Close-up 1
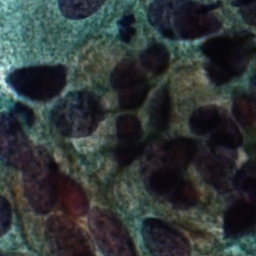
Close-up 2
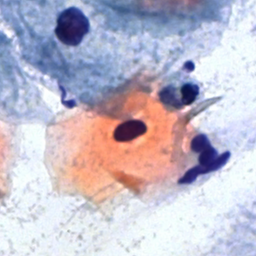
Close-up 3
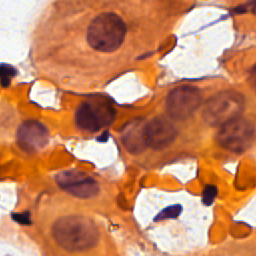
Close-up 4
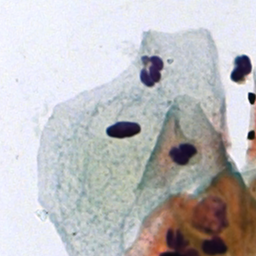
Conventional Pap smear, Papanicolaou stain, 40x objective.
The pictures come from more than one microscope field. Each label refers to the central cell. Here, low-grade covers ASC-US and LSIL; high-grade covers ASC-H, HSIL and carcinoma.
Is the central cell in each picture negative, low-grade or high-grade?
Close-up 1: high-grade squamous abnormality (ASC-H, HSIL or carcinoma)
Close-up 2: NILM
Close-up 3: NILM
Close-up 4: NILM